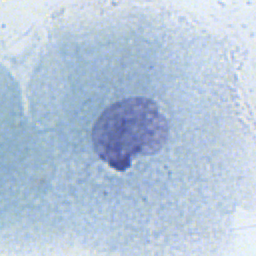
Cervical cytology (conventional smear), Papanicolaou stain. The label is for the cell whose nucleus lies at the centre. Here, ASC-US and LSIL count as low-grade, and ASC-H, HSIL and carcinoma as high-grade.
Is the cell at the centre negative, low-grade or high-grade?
Seen here: low-grade.